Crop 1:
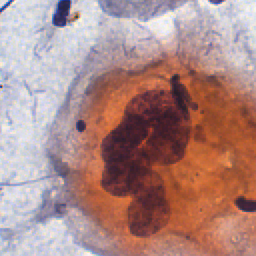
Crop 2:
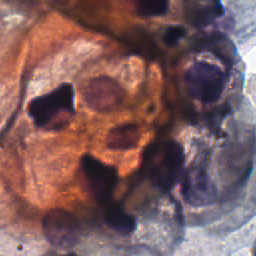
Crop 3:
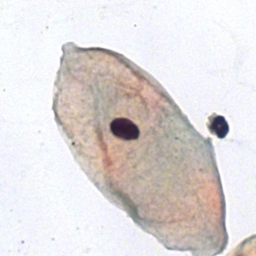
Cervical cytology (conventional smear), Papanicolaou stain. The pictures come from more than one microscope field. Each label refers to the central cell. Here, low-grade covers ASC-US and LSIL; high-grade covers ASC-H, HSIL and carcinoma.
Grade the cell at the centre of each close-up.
Crop 1: low-grade (ASC-US or LSIL)
Crop 2: low-grade (ASC-US or LSIL)
Crop 3: NILM